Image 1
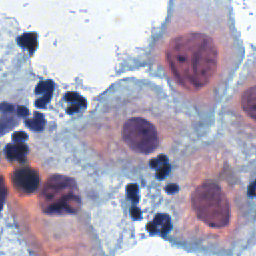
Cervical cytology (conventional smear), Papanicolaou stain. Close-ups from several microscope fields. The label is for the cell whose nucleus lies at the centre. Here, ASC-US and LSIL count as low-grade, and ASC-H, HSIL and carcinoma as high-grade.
Interpretation: negative for intraepithelial lesion or malignancy (NILM).
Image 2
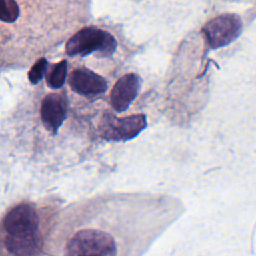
Classified as negative for intraepithelial lesion or malignancy (NILM).
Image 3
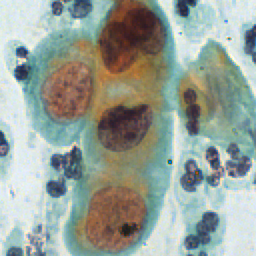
Seen here: high-grade squamous abnormality (ASC-H, HSIL or carcinoma).